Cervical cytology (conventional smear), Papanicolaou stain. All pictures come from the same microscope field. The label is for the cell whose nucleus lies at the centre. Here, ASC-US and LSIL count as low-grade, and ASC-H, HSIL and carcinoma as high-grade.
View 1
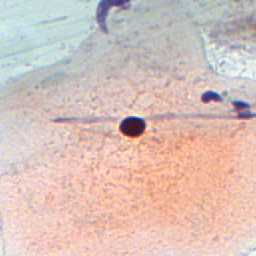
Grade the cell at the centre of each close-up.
NILM.
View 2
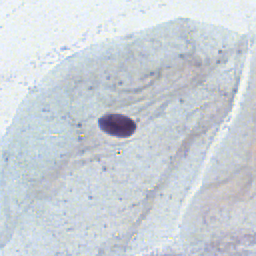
Classified as NILM.